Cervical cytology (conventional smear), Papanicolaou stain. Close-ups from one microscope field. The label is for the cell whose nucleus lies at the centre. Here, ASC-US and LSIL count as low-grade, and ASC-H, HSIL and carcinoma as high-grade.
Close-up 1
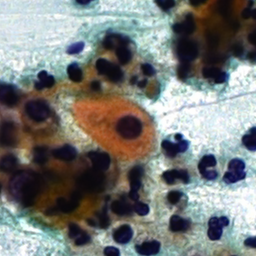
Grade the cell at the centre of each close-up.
Read as low-grade (ASC-US or LSIL).
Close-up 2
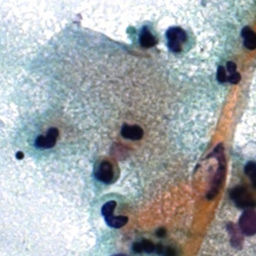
Negative (NILM).
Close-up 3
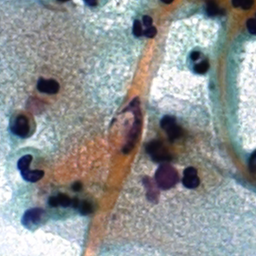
High-grade.
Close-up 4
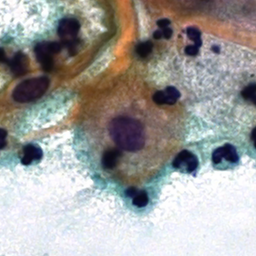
Read as low-grade (ASC-US or LSIL).
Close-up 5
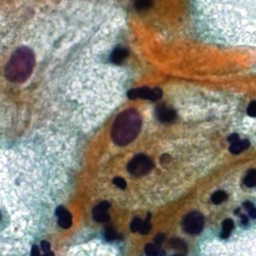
Read as low-grade (ASC-US or LSIL).